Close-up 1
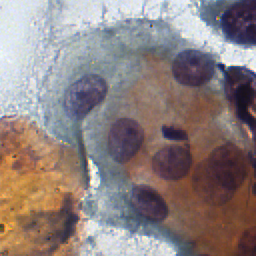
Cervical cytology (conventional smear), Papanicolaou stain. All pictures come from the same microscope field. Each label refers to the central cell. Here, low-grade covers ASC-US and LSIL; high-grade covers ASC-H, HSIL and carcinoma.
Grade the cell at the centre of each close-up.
Classified as low-grade.
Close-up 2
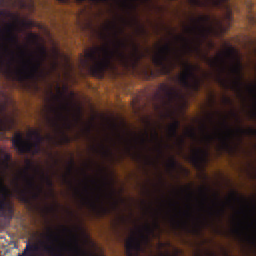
Interpretation: high-grade range, ASC-H to squamous cell carcinoma.
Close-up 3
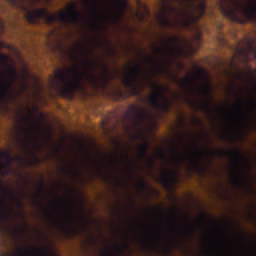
Read as high-grade range, ASC-H to squamous cell carcinoma.
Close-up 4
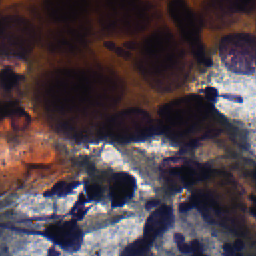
Seen here: high-grade range, ASC-H to squamous cell carcinoma.